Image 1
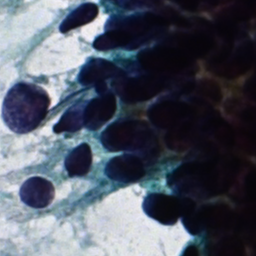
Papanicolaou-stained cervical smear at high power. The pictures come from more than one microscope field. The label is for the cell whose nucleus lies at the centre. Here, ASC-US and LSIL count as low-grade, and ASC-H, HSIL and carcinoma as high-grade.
{"grade": "high-grade"}
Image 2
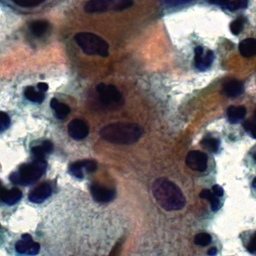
{"grade": "low-grade"}
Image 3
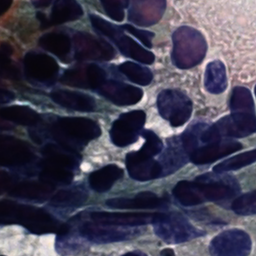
{"grade": "high-grade"}
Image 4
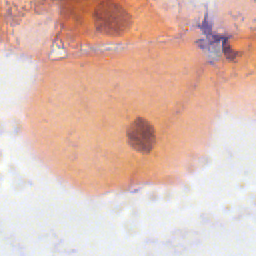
{"grade": "NILM"}
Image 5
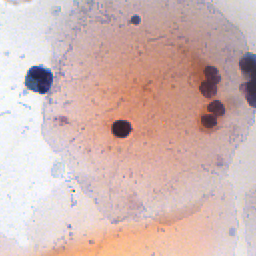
{"grade": "NILM"}
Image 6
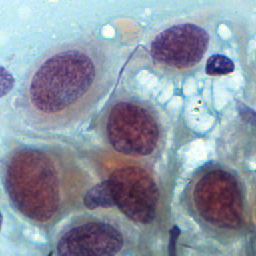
{"grade": "high-grade"}